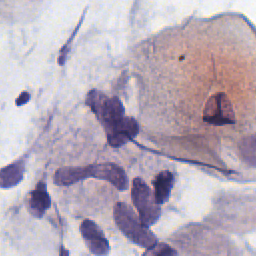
Papanicolaou-stained cervical smear at high power.
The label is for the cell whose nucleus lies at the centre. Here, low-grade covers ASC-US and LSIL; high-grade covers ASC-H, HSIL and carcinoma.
Seen here: negative (NILM).